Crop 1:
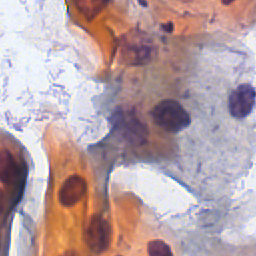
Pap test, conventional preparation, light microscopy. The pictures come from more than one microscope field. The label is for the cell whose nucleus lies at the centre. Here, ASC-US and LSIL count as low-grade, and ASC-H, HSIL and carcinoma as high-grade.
Grade: negative (NILM)
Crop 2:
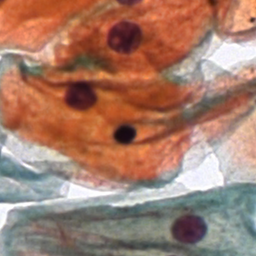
Grade: negative (NILM)
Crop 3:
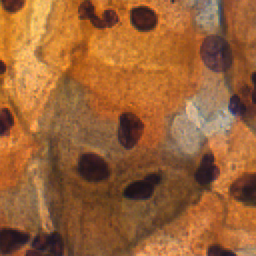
Grade: negative (NILM)
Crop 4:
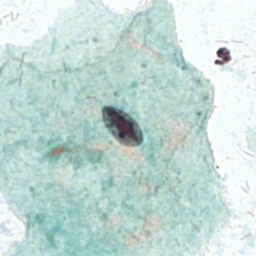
Grade: negative (NILM)